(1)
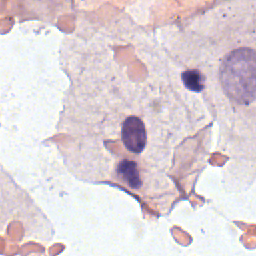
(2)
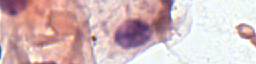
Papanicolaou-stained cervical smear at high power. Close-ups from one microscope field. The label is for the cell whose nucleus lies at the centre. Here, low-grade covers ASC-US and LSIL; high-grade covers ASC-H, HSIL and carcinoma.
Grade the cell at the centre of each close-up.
Image 1: negative for intraepithelial lesion or malignancy (NILM)
Image 2: negative for intraepithelial lesion or malignancy (NILM)